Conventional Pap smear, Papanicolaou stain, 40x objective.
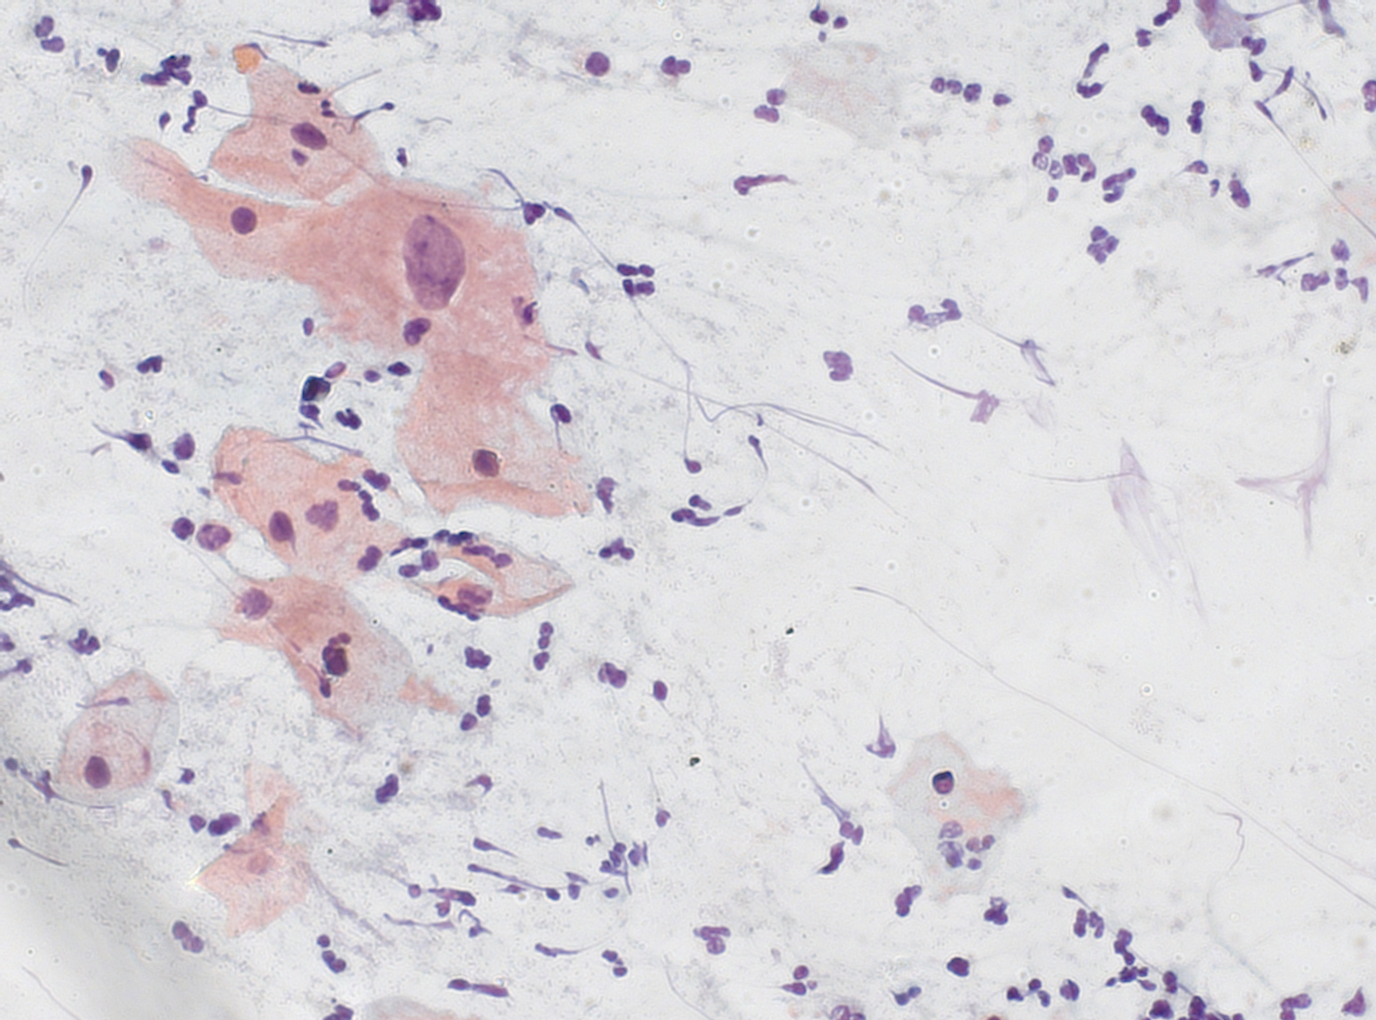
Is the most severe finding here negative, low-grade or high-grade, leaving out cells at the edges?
Low-grade (ASC-US or LSIL).
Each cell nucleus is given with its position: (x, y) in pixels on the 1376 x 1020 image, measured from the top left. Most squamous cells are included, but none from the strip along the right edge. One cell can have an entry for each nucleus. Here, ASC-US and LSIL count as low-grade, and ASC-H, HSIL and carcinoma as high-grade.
1. NILM: (304, 131)
2. NILM: (247, 222)
3. Low-grade: (435, 261)
4. NILM: (485, 457)
5. NILM: (283, 521)
6. NILM: (338, 663)
7. NILM: (99, 773)
8. NILM: (938, 781)